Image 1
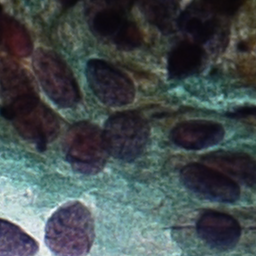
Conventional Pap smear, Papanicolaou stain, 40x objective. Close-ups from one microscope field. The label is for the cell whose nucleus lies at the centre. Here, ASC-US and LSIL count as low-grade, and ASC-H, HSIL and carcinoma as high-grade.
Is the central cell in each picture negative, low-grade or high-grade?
Seen here: high-grade.
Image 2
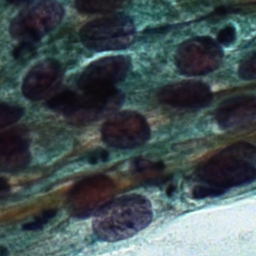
Classified as high-grade.
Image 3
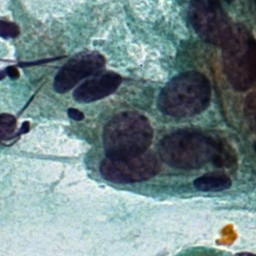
High-grade.
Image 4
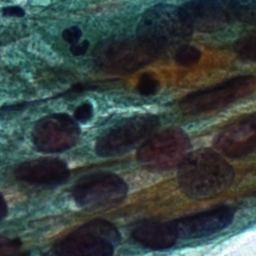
Classified as high-grade.
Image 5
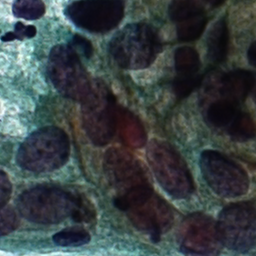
Read as high-grade.
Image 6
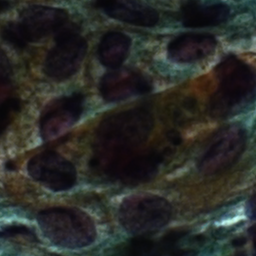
Interpretation: high-grade.
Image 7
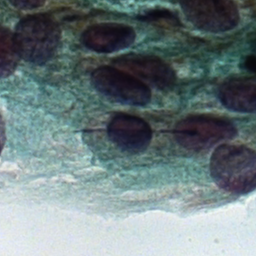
Seen here: high-grade.
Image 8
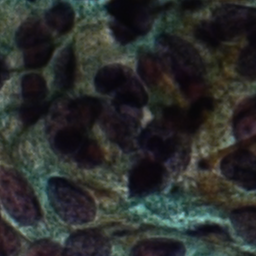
Interpretation: high-grade.